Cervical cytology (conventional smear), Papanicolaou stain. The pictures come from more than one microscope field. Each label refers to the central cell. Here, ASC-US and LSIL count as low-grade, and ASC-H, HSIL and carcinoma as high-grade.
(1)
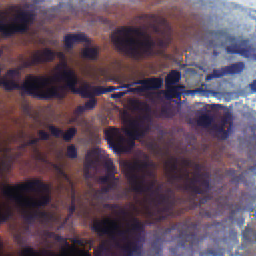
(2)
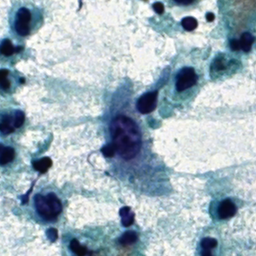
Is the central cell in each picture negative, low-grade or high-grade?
Image 1: NILM
Image 2: high-grade